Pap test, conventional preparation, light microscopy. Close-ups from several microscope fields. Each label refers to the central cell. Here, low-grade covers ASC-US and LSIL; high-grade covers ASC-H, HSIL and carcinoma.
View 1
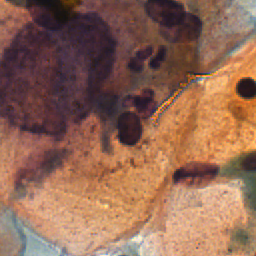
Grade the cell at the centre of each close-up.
Interpretation: negative for intraepithelial lesion or malignancy (NILM).
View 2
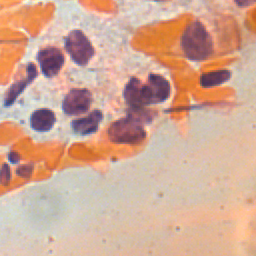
Negative for intraepithelial lesion or malignancy (NILM).
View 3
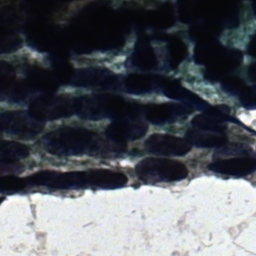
Seen here: high-grade range, ASC-H to squamous cell carcinoma.
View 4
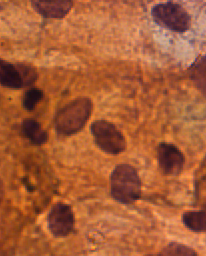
Seen here: negative for intraepithelial lesion or malignancy (NILM).
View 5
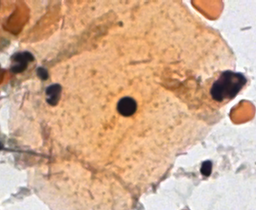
Classified as negative for intraepithelial lesion or malignancy (NILM).